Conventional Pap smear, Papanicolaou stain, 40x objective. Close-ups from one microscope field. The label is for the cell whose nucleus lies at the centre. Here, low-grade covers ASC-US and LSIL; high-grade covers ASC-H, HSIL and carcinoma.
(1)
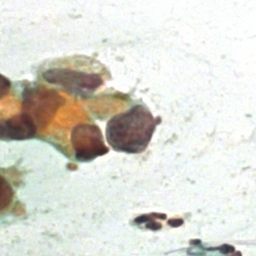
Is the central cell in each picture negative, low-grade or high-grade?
Read as high-grade.
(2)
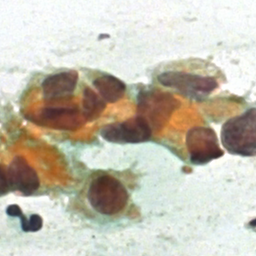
Classified as high-grade.